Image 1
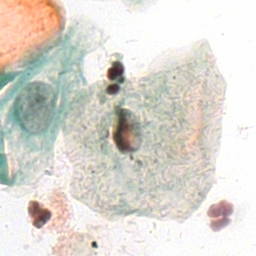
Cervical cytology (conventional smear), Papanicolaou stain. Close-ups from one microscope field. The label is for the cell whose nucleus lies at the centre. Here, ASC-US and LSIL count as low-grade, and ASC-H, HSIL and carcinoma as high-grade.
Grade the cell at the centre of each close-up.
Read as negative (NILM).
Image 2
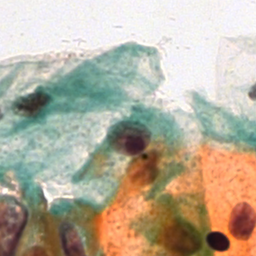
Classified as negative (NILM).
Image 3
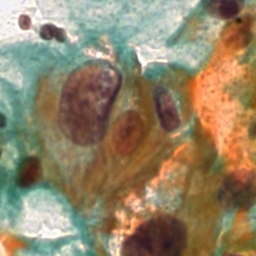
Interpretation: negative (NILM).
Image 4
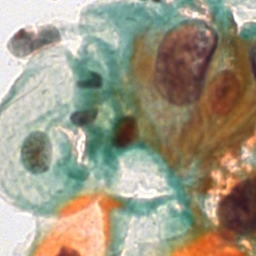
Interpretation: negative (NILM).
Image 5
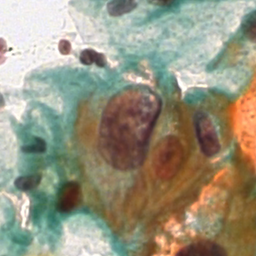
Classified as low-grade range, ASC-US to LSIL.
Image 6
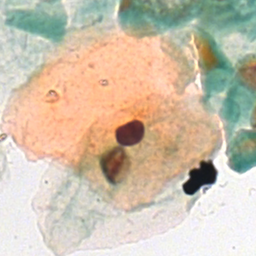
Classified as negative (NILM).
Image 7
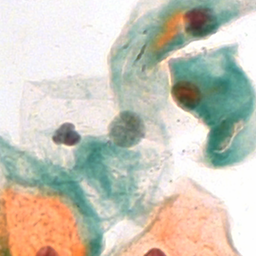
Classified as negative (NILM).
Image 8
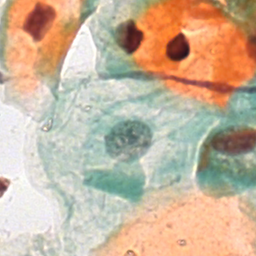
Classified as negative (NILM).